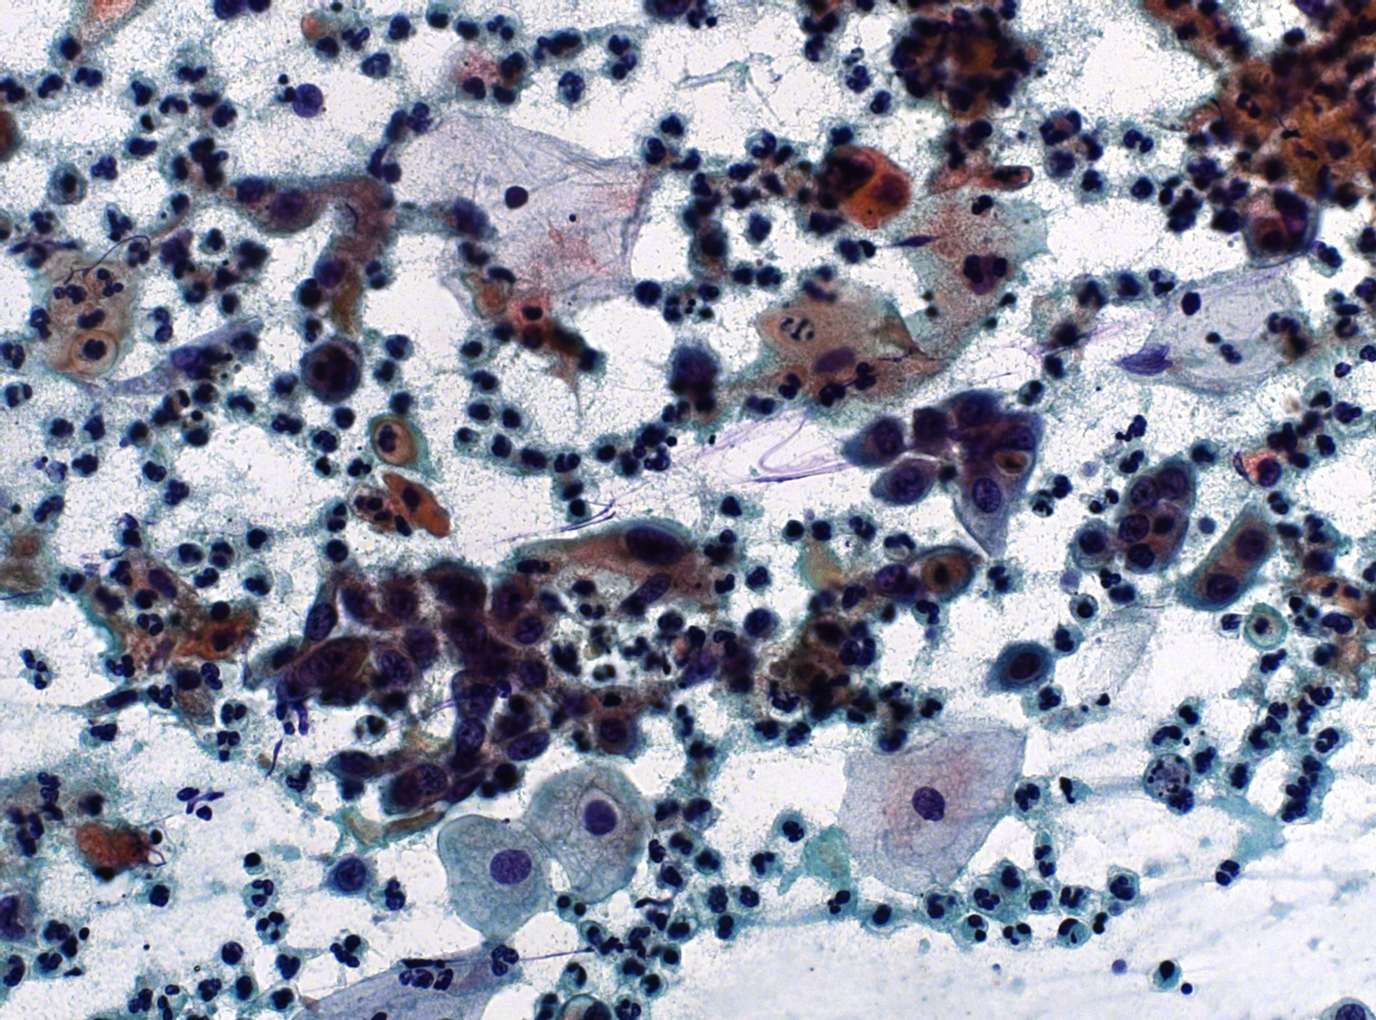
Conventional Pap smear, Papanicolaou stain, 40x objective.
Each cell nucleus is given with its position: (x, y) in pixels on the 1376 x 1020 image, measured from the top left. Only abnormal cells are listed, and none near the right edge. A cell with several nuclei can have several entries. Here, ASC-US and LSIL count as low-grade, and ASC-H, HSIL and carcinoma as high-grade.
High-grade squamous abnormality (ASC-H, HSIL or carcinoma): (317, 364); (336, 379); (969, 410); (932, 423); (890, 434); (1020, 438); (979, 446); (1183, 483); (913, 484); (1148, 493); (1138, 520); (1257, 540); (654, 549); (1144, 554); (1227, 588); (647, 591); (507, 604); (323, 622); (462, 624); (533, 624); (422, 647); (1027, 663); (328, 665); (473, 690); (475, 734); (528, 739); (429, 784); (349, 877)
Low-grade: (931, 801); (598, 813); (514, 864)
Highest grade among these cells: high-grade range, ASC-H to squamous cell carcinoma.